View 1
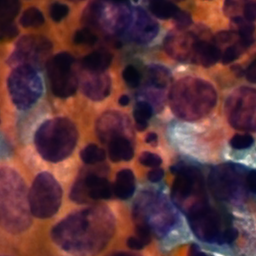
Papanicolaou-stained cervical smear at high power.
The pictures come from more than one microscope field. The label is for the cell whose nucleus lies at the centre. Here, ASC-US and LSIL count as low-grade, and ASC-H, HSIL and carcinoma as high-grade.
Seen here: high-grade.
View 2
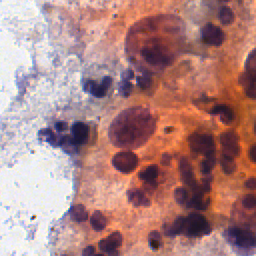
Read as low-grade.
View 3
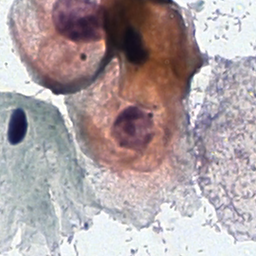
Interpretation: low-grade.
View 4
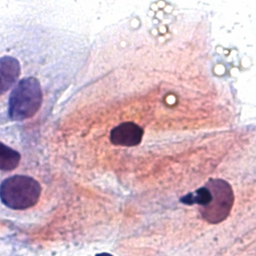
Negative for intraepithelial lesion or malignancy (NILM).
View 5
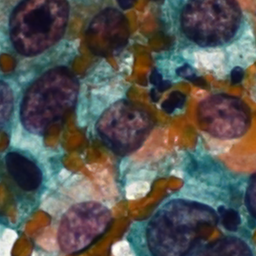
Seen here: high-grade.
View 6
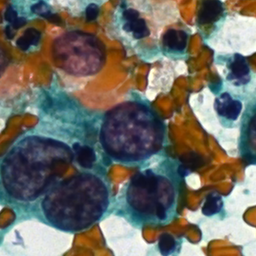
Read as high-grade.